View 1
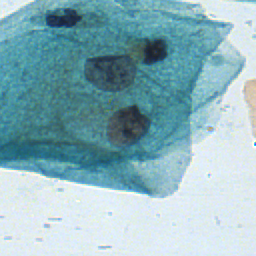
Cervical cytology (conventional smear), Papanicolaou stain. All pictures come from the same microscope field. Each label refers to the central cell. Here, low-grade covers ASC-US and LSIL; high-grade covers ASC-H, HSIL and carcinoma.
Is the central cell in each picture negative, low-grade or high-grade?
Classified as NILM.
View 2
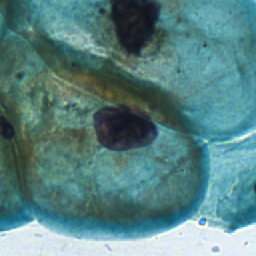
Seen here: low-grade range, ASC-US to LSIL.
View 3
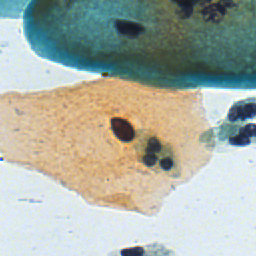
Read as NILM.
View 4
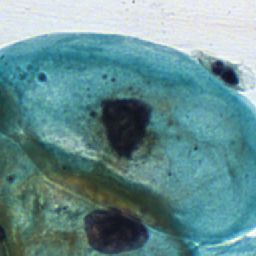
Read as low-grade range, ASC-US to LSIL.